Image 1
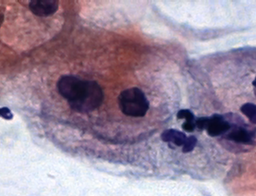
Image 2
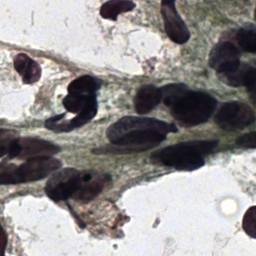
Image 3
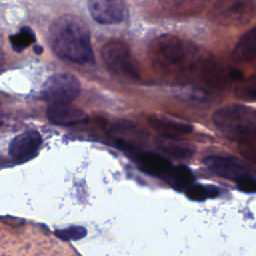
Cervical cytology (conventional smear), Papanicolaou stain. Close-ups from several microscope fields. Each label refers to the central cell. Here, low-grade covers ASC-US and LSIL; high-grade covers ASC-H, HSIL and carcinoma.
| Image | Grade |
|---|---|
| 1 | negative for intraepithelial lesion or malignancy (NILM) |
| 2 | high-grade squamous abnormality (ASC-H, HSIL or carcinoma) |
| 3 | high-grade squamous abnormality (ASC-H, HSIL or carcinoma) |